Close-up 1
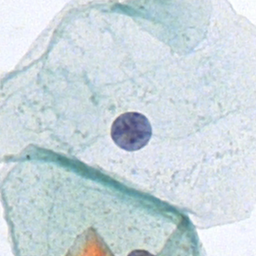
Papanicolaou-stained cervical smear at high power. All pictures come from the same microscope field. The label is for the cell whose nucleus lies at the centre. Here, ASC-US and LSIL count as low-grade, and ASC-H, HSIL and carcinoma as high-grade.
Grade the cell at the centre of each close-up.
Negative (NILM).
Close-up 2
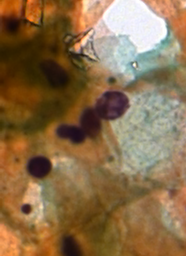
Read as negative (NILM).
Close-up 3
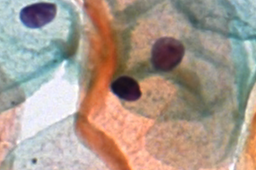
Read as negative (NILM).
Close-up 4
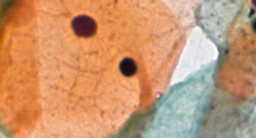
Negative (NILM).
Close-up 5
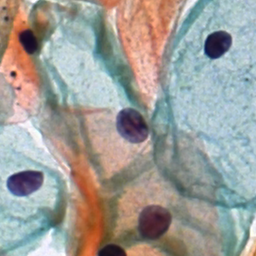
Negative (NILM).
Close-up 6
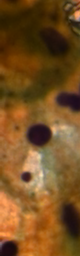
Negative (NILM).
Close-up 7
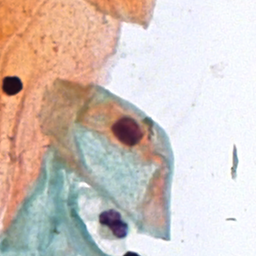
Read as negative (NILM).
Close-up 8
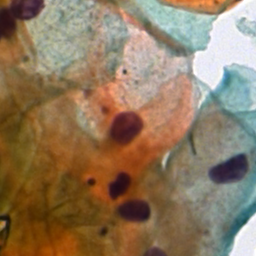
Negative (NILM).